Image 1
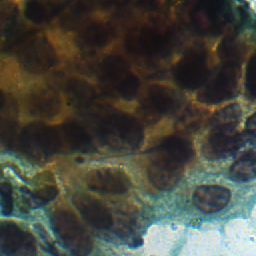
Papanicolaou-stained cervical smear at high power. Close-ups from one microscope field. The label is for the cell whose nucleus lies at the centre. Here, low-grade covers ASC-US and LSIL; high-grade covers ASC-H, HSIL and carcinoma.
Classified as high-grade (ASC-H or worse).
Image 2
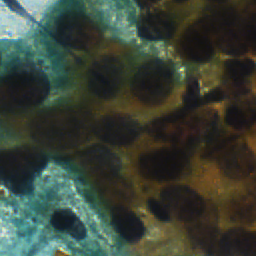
Read as high-grade (ASC-H or worse).
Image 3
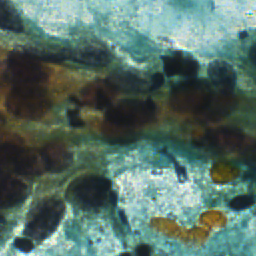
Seen here: high-grade (ASC-H or worse).
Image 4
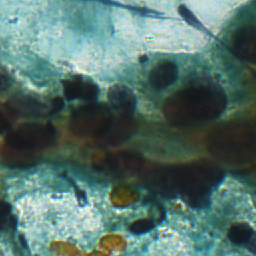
Read as high-grade (ASC-H or worse).
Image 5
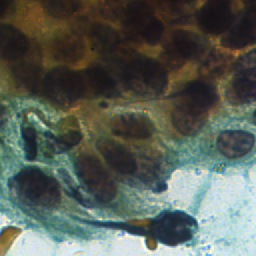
Interpretation: high-grade (ASC-H or worse).
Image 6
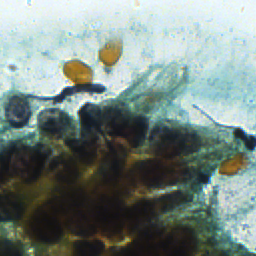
Seen here: high-grade (ASC-H or worse).
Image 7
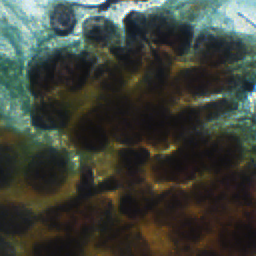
Interpretation: high-grade (ASC-H or worse).
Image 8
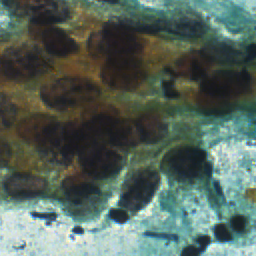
Classified as high-grade (ASC-H or worse).